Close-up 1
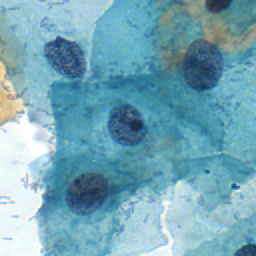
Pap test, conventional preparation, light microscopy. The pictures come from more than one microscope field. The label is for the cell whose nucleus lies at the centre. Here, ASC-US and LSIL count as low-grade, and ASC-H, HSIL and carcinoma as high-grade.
Negative (NILM).
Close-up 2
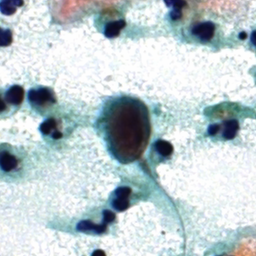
Seen here: high-grade.
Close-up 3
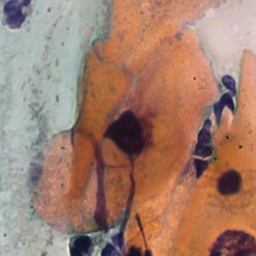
Seen here: low-grade (ASC-US or LSIL).